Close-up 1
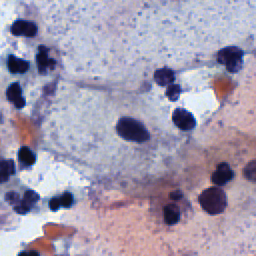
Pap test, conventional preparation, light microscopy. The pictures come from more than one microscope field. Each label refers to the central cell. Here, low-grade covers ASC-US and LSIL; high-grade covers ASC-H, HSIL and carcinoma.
Classified as negative (NILM).
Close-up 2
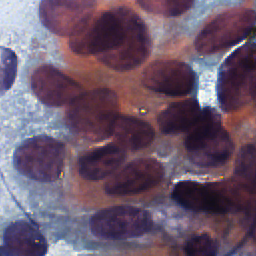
High-grade.
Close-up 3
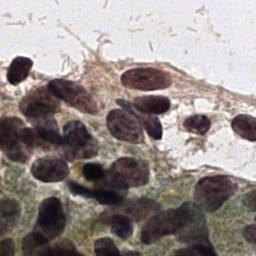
Interpretation: high-grade.
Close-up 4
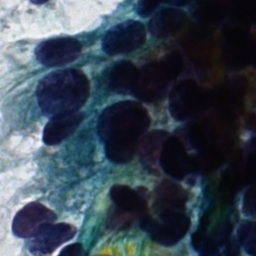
High-grade.
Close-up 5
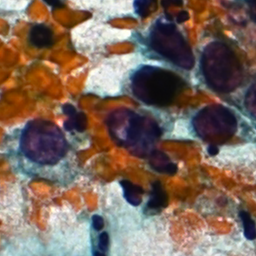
High-grade.